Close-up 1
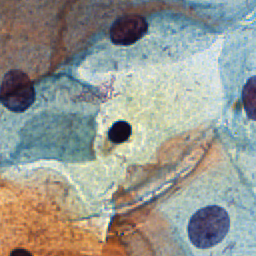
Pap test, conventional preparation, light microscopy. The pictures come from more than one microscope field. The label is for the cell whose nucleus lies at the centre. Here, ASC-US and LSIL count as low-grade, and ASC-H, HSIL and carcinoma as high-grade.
Grade: negative (NILM)
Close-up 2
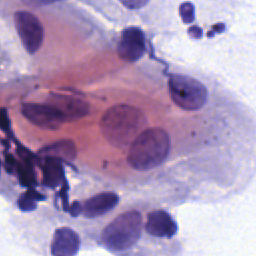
Grade: negative (NILM)
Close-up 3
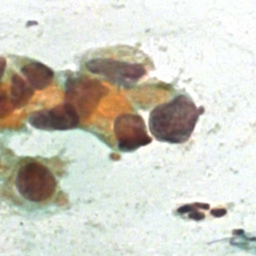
Grade: high-grade (ASC-H or worse)
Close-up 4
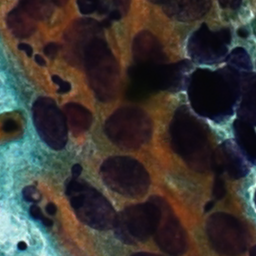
Grade: high-grade (ASC-H or worse)